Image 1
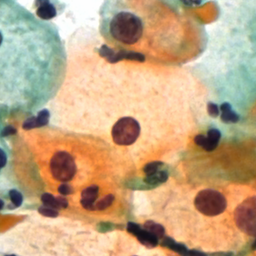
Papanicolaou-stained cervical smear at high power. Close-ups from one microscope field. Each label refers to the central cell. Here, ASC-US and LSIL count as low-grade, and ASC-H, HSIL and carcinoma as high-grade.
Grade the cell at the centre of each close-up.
Classified as NILM.
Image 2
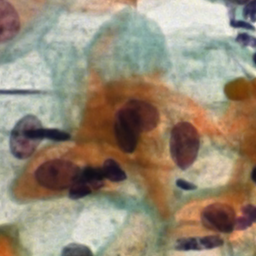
Read as NILM.
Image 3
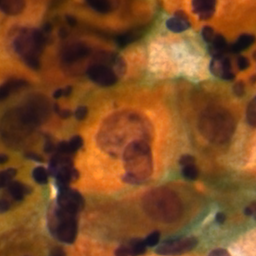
Interpretation: atypical or low-grade squamous change (ASC-US or LSIL).
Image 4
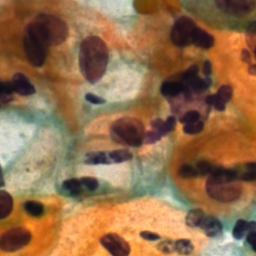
Interpretation: NILM.
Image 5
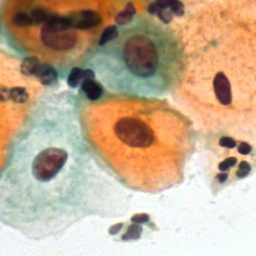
Classified as NILM.